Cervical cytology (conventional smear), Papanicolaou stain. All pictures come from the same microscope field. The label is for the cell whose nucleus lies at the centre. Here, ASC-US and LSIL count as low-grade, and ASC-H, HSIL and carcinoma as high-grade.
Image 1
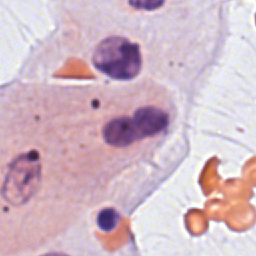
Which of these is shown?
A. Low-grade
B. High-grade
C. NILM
C. NILM
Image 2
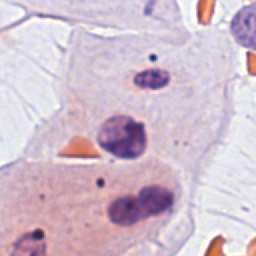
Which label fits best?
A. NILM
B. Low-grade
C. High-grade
B. Low-grade
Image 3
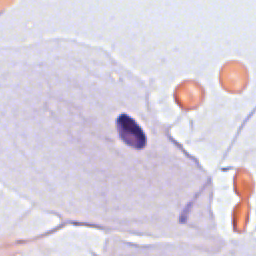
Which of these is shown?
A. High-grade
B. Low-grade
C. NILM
C. NILM